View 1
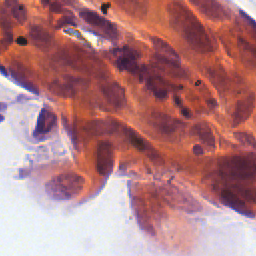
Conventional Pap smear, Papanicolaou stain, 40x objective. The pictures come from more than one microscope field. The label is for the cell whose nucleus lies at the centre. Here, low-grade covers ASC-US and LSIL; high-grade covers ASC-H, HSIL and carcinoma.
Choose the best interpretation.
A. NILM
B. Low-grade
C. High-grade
B. Low-grade
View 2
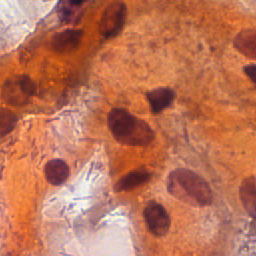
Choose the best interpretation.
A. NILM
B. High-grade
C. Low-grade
A. NILM
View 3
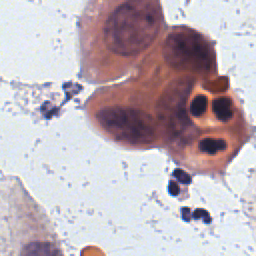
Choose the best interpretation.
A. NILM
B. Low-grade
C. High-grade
C. High-grade